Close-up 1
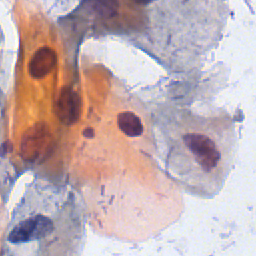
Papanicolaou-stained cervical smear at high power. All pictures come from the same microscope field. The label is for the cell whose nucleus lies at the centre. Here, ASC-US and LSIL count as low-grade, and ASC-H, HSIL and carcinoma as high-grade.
Grade: NILM
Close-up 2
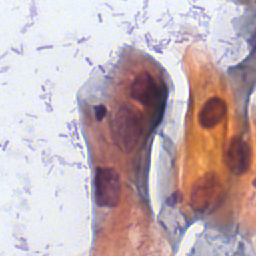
Grade: low-grade range, ASC-US to LSIL
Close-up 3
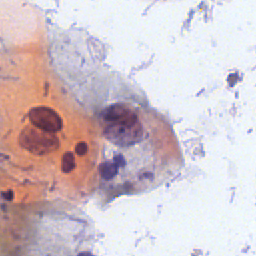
Grade: low-grade range, ASC-US to LSIL
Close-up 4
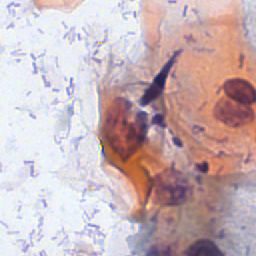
Grade: low-grade range, ASC-US to LSIL
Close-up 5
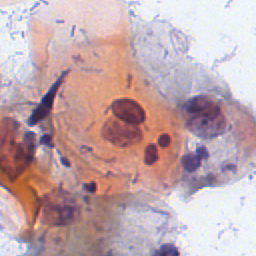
Grade: NILM
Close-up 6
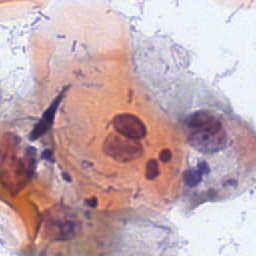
Grade: NILM